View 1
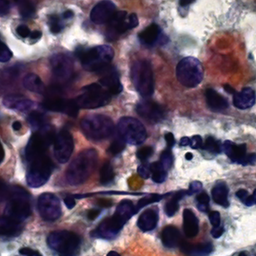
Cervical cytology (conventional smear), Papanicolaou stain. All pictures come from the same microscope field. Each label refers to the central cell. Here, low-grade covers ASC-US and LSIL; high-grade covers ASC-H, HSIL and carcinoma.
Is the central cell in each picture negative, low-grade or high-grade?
Seen here: high-grade range, ASC-H to squamous cell carcinoma.
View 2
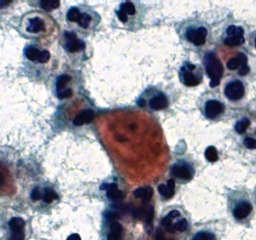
Negative for intraepithelial lesion or malignancy (NILM).
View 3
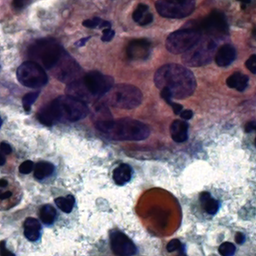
Read as high-grade range, ASC-H to squamous cell carcinoma.
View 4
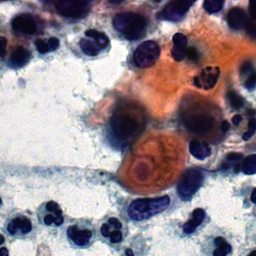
Read as high-grade range, ASC-H to squamous cell carcinoma.
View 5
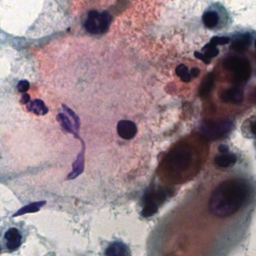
Interpretation: negative for intraepithelial lesion or malignancy (NILM).